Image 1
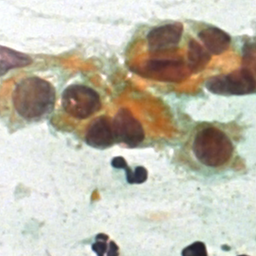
Papanicolaou-stained cervical smear at high power.
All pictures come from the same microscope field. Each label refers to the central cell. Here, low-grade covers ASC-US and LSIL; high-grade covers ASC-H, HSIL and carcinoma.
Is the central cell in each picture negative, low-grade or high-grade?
Interpretation: high-grade.
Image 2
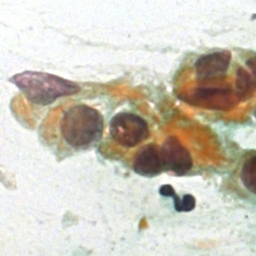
High-grade.
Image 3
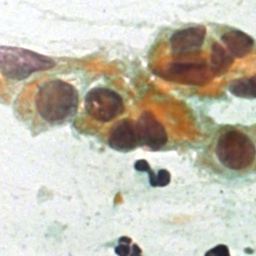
Read as high-grade.
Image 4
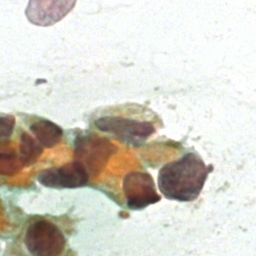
Classified as high-grade.
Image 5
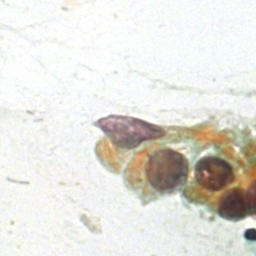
Read as high-grade.
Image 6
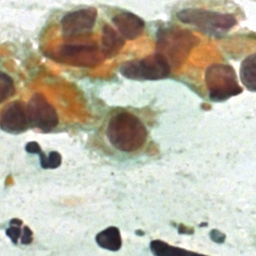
Read as high-grade.
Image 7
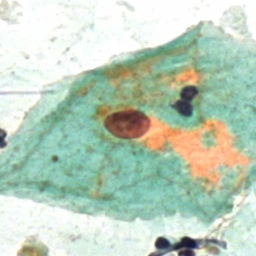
Interpretation: negative for intraepithelial lesion or malignancy (NILM).